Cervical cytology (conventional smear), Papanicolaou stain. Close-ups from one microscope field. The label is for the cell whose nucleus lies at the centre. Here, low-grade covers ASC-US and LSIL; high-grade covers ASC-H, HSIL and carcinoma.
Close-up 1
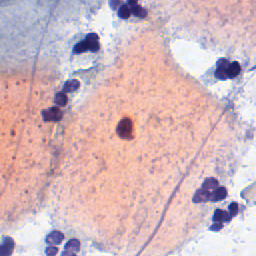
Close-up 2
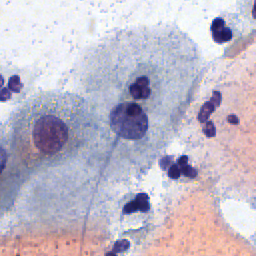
Close-up 1: NILM
Close-up 2: NILM